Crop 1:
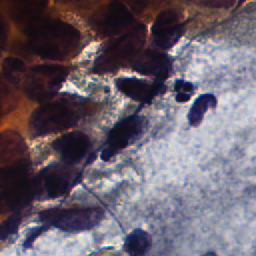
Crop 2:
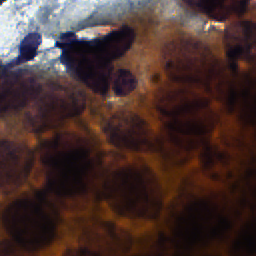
Papanicolaou-stained cervical smear at high power.
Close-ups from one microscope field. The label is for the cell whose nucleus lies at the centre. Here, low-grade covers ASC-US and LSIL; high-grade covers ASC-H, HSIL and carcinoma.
Crop 1: high-grade (ASC-H or worse)
Crop 2: high-grade (ASC-H or worse)